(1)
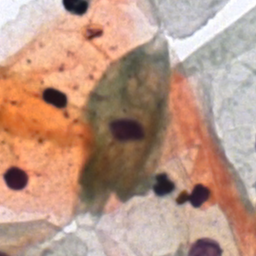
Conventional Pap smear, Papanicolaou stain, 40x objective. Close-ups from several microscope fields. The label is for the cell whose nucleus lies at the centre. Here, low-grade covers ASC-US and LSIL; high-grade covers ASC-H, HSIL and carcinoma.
Seen here: NILM.
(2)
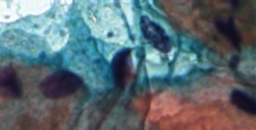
NILM.
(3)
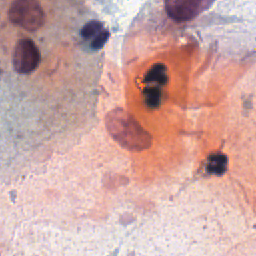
NILM.
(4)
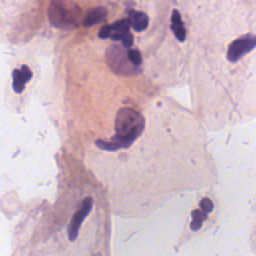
Classified as NILM.
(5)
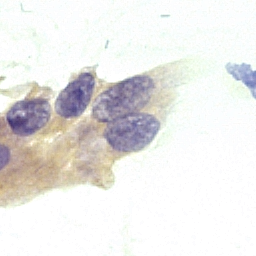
Read as NILM.
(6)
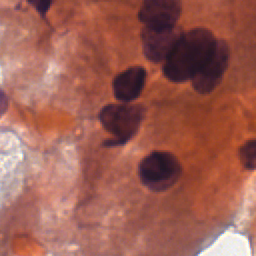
Interpretation: NILM.